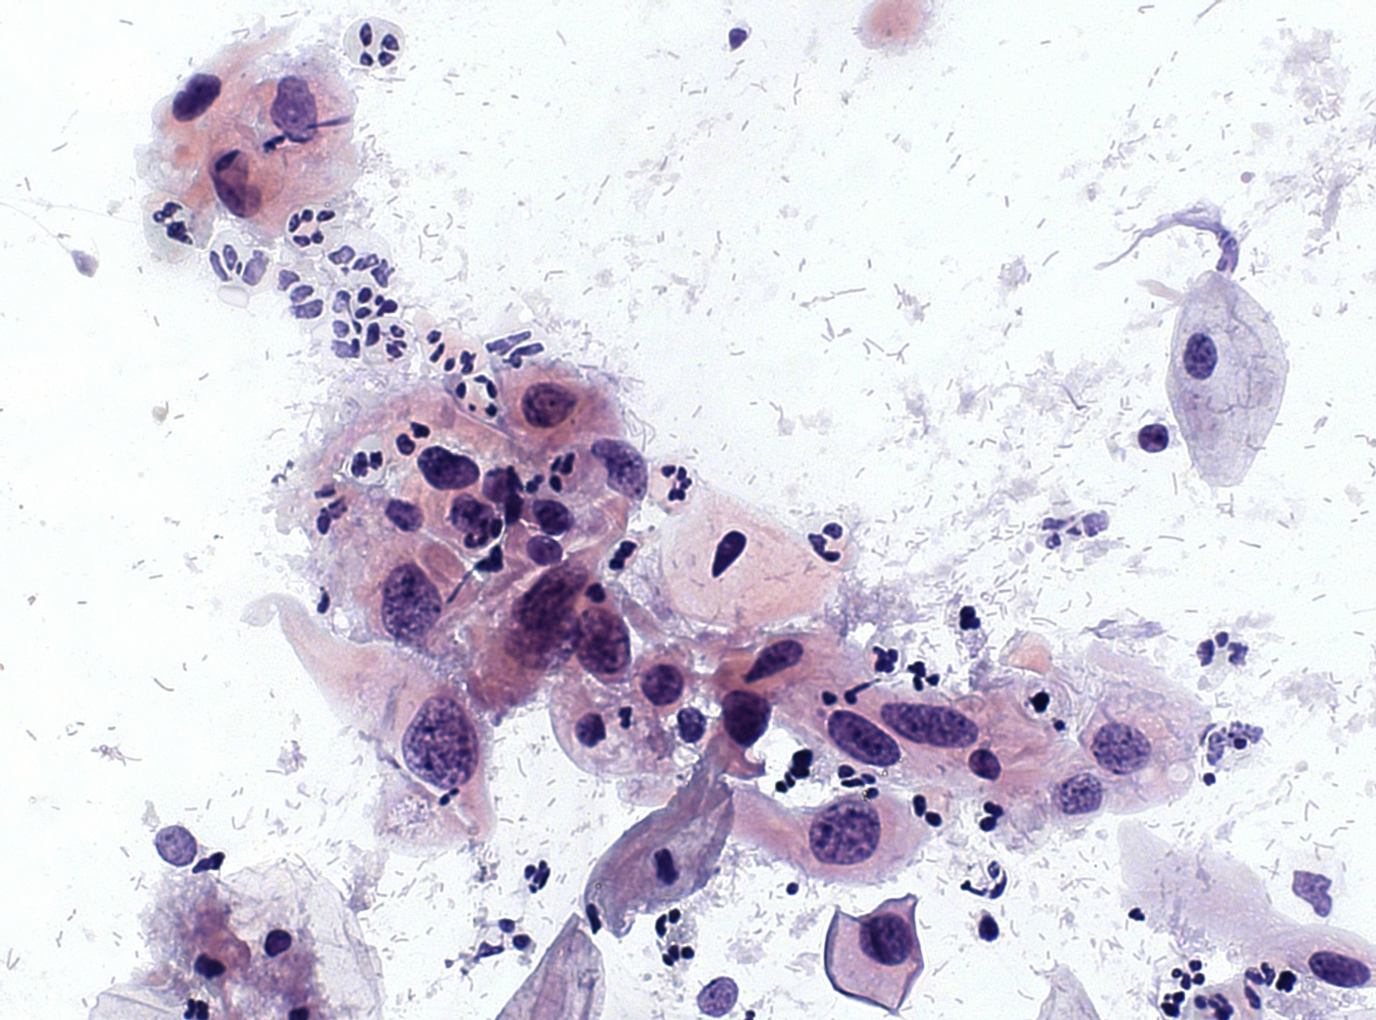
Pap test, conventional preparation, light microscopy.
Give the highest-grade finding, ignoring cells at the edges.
Low-grade (ASC-US or LSIL).
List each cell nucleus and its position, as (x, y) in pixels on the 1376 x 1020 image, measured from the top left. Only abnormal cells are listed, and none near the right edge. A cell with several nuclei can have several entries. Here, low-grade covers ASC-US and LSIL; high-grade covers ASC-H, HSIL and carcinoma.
- (198, 89): low-grade
- (298, 106): low-grade
- (236, 181): low-grade
- (549, 400): low-grade
- (628, 462): low-grade
- (446, 465): low-grade
- (506, 487): low-grade
- (559, 511): low-grade
- (404, 513): low-grade
- (475, 516): low-grade
- (544, 549): low-grade
- (730, 553): low-grade
- (553, 596): low-grade
- (411, 602): low-grade
- (543, 630): low-grade
- (602, 638): low-grade
- (773, 662): low-grade
- (664, 683): low-grade
- (748, 714): low-grade
- (911, 716): low-grade
- (694, 722): low-grade
- (950, 725): low-grade
- (592, 727): low-grade
- (864, 741): low-grade
- (442, 744): low-grade
- (1123, 746): low-grade
- (1081, 791): low-grade
- (845, 833): low-grade
- (888, 939): low-grade